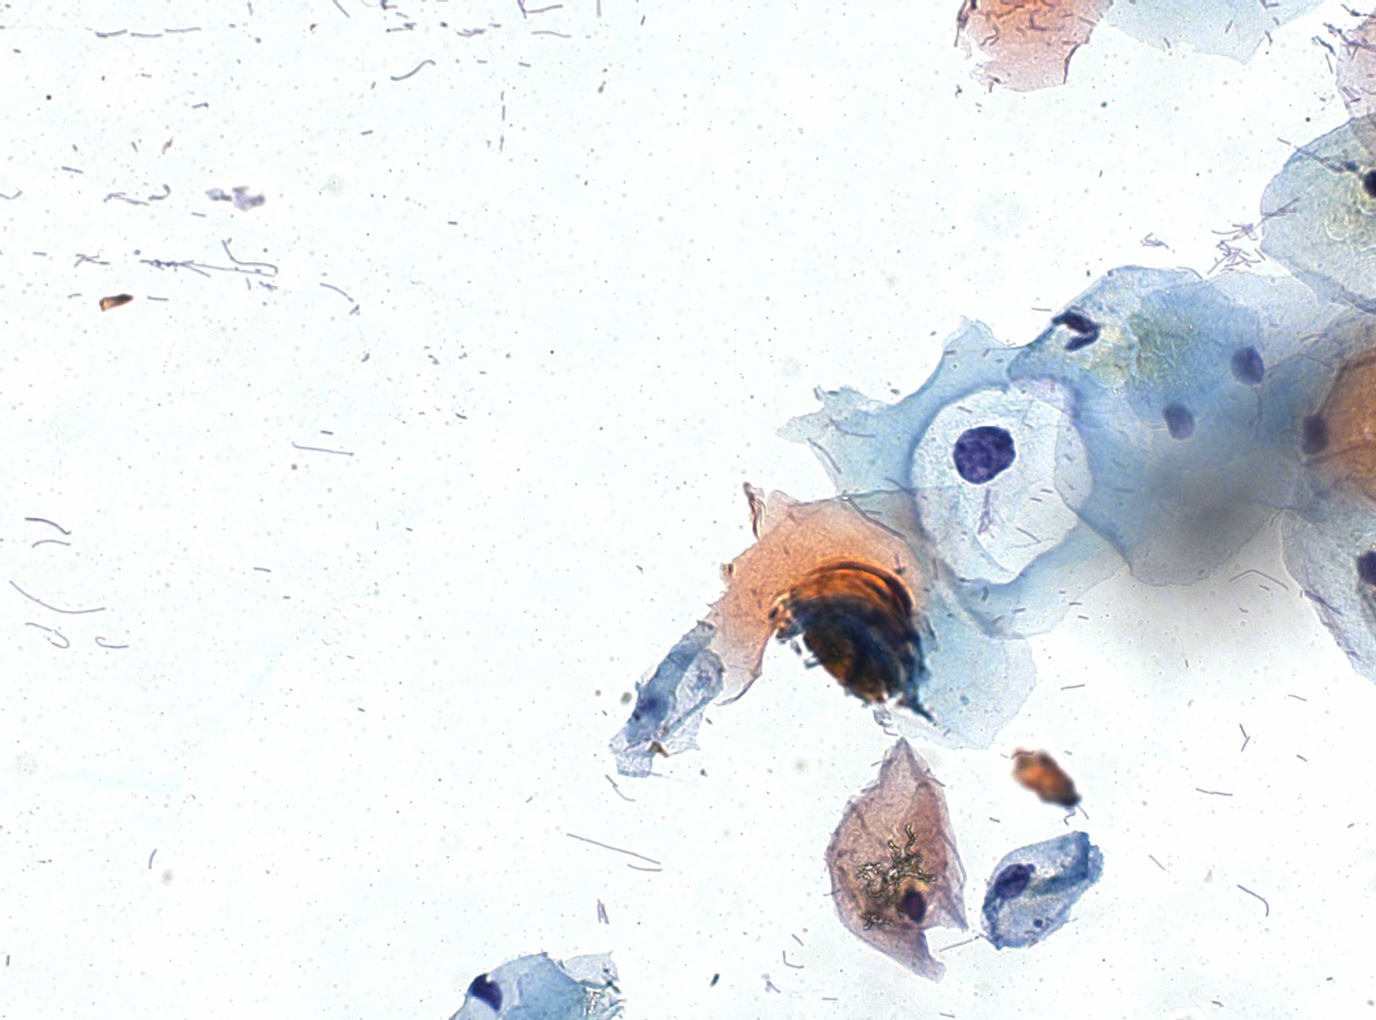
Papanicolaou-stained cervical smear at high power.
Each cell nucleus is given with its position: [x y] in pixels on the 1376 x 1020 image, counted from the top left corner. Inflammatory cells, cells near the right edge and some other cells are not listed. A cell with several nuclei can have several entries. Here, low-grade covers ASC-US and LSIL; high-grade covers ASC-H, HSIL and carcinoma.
1. NILM: [1254 366]
2. NILM: [1177 416]
3. Low-grade: [983 450]
4. NILM: [1012 875]
5. NILM: [910 900]
Listed nuclei by grade: 4 NILM and 1 low-grade.
Most severe finding listed: low-grade range, ASC-US to LSIL.